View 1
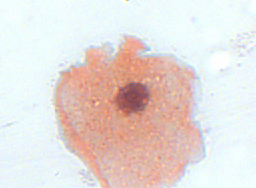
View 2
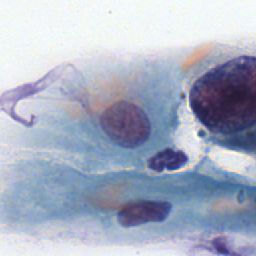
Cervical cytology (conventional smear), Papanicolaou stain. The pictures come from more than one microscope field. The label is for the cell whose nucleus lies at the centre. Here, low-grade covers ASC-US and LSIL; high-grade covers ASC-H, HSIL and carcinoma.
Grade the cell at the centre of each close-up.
View 1: NILM
View 2: NILM